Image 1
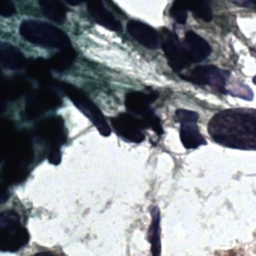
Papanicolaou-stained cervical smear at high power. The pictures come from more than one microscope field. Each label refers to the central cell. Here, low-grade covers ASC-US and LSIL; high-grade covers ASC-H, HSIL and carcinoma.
High-grade (ASC-H or worse).
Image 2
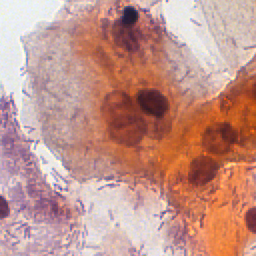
Classified as negative for intraepithelial lesion or malignancy (NILM).
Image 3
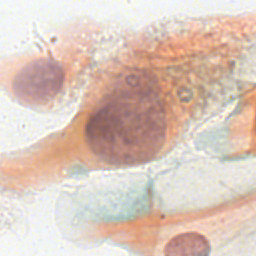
Interpretation: low-grade.
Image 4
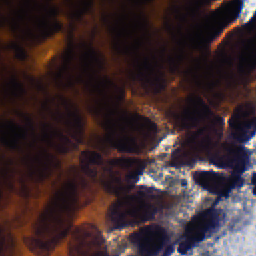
High-grade (ASC-H or worse).